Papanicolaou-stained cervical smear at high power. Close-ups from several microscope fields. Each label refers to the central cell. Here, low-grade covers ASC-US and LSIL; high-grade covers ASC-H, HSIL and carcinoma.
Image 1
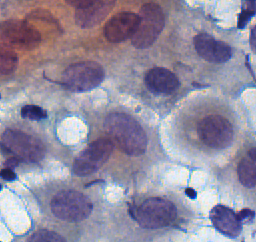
NILM.
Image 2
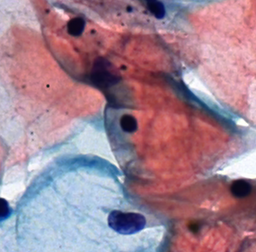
Classified as NILM.
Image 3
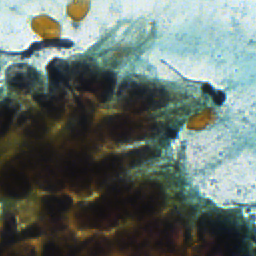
Seen here: high-grade squamous abnormality (ASC-H, HSIL or carcinoma).
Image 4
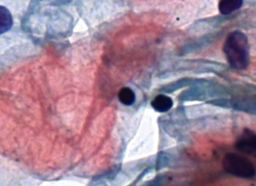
Classified as NILM.
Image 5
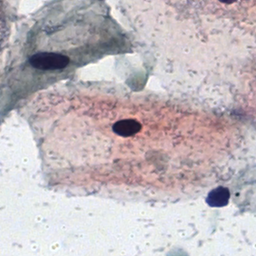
Classified as NILM.
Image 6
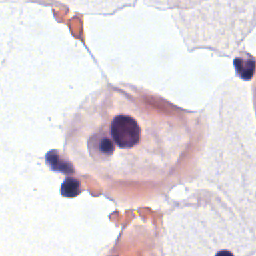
Low-grade range, ASC-US to LSIL.
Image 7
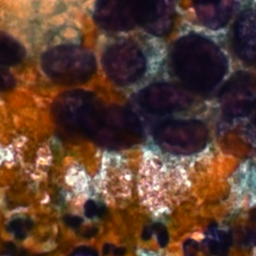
Classified as high-grade squamous abnormality (ASC-H, HSIL or carcinoma).
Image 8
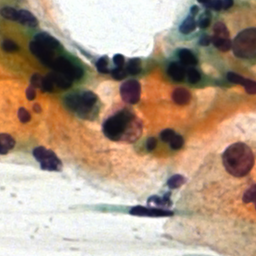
Classified as NILM.